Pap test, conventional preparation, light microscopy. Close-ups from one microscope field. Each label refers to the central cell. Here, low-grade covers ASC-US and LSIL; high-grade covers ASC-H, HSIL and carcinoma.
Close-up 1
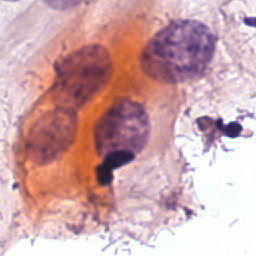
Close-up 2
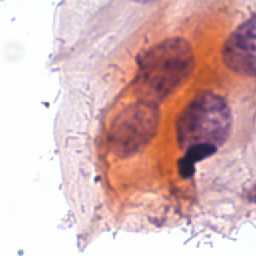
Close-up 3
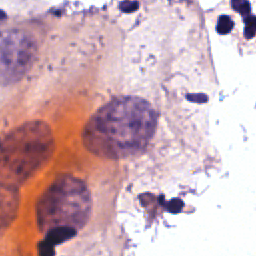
Close-up 1: low-grade
Close-up 2: low-grade
Close-up 3: low-grade